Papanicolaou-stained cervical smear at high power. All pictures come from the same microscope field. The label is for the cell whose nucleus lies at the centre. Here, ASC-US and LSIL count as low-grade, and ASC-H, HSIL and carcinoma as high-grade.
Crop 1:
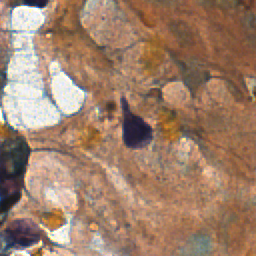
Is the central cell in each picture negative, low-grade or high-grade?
Classified as low-grade range, ASC-US to LSIL.
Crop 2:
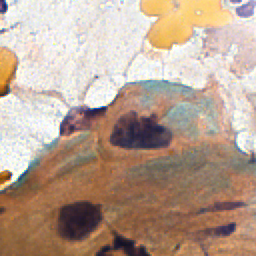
Low-grade range, ASC-US to LSIL.
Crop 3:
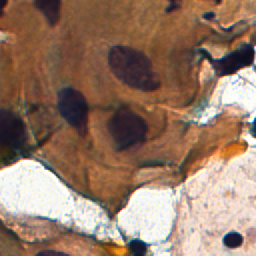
Low-grade range, ASC-US to LSIL.
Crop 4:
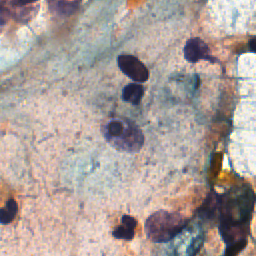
Classified as NILM.
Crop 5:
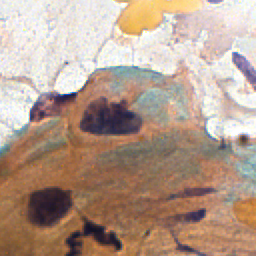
Seen here: low-grade range, ASC-US to LSIL.